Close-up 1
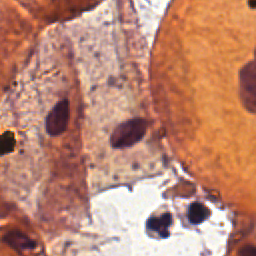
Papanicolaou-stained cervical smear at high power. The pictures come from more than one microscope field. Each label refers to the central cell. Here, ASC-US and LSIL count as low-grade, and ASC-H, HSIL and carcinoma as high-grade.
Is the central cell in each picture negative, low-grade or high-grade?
Classified as negative for intraepithelial lesion or malignancy (NILM).
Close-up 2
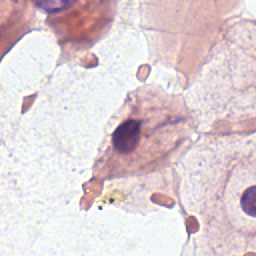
Classified as negative for intraepithelial lesion or malignancy (NILM).